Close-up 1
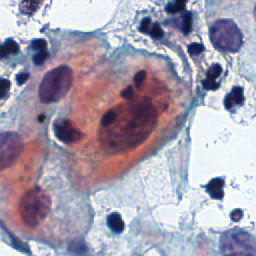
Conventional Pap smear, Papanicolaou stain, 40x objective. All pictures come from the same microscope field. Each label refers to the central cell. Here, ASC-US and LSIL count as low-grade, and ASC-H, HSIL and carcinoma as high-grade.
Read as low-grade (ASC-US or LSIL).
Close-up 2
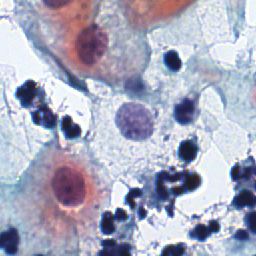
Seen here: negative (NILM).
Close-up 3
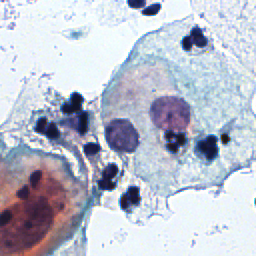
Read as negative (NILM).
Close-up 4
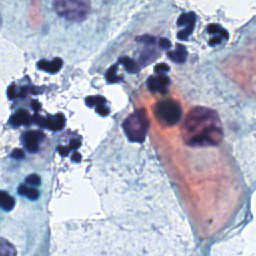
Classified as negative (NILM).
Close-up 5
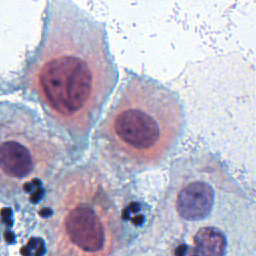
Read as negative (NILM).
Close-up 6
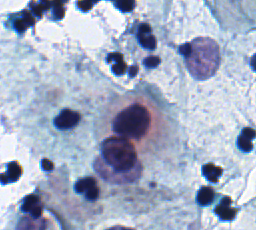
Interpretation: negative (NILM).